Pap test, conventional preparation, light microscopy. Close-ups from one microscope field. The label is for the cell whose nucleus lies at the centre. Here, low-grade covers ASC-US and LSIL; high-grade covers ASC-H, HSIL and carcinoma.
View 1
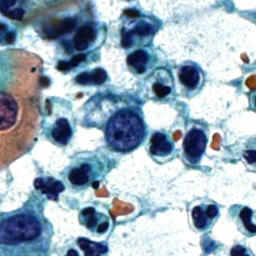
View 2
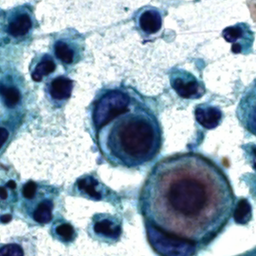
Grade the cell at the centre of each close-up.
View 1: high-grade range, ASC-H to squamous cell carcinoma
View 2: high-grade range, ASC-H to squamous cell carcinoma